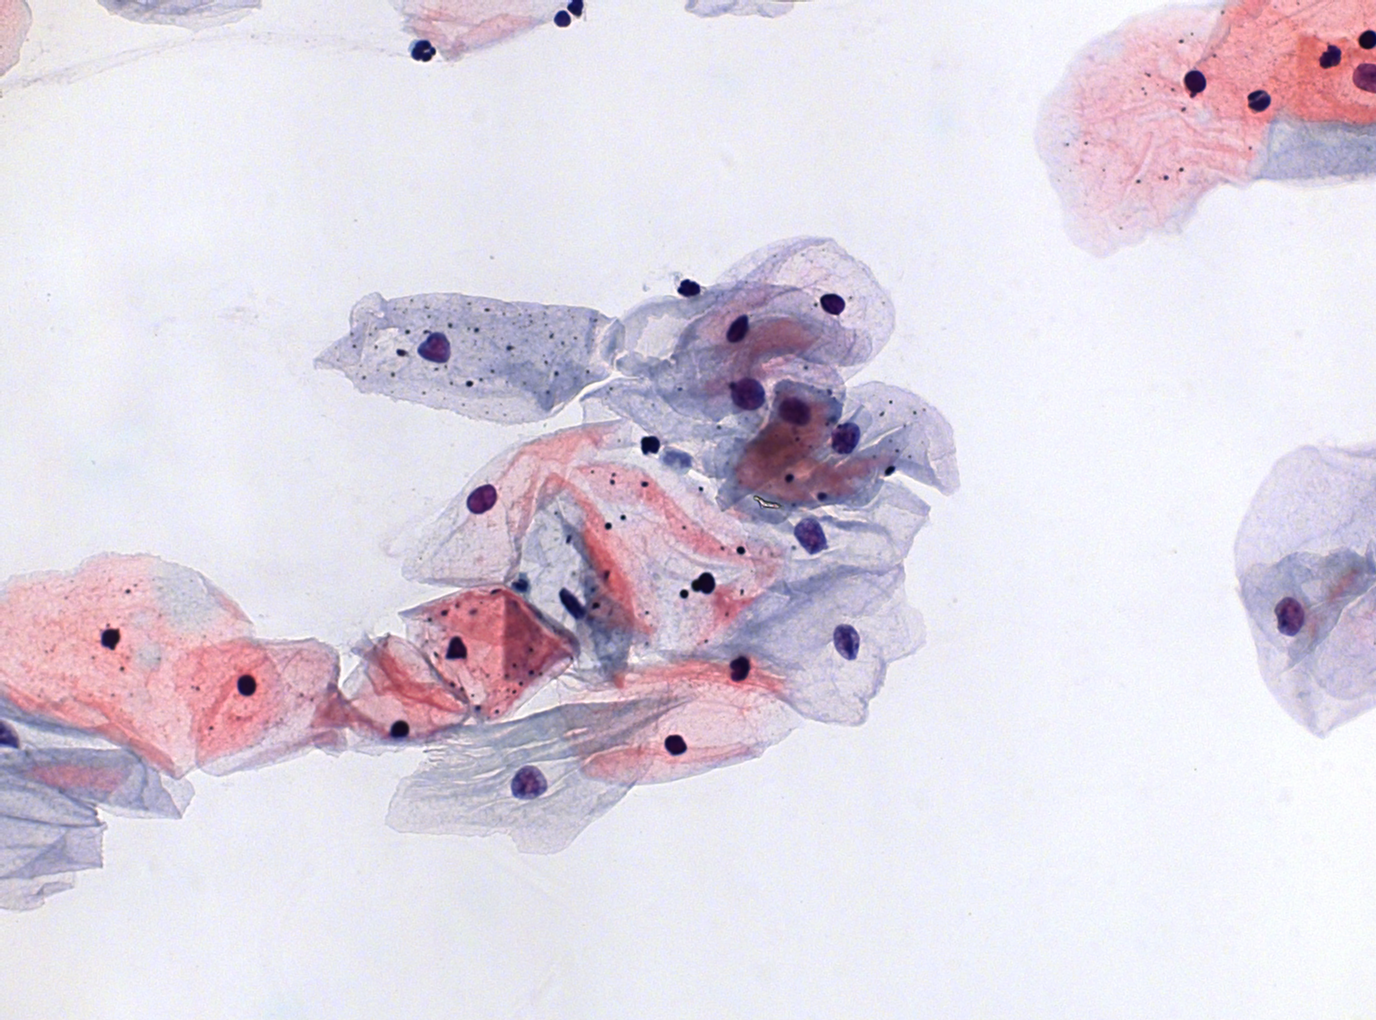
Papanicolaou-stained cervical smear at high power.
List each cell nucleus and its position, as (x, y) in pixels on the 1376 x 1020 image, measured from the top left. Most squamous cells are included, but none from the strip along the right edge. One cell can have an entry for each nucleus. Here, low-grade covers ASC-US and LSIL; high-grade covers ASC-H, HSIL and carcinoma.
Negative (NILM): (1194, 79); (1261, 96); (833, 303); (739, 327); (437, 344); (751, 394); (797, 413); (846, 435); (484, 498); (809, 534); (708, 583); (577, 607); (112, 638); (851, 645); (460, 649); (741, 670); (250, 684); (402, 727); (6, 735); (679, 744); (530, 781)
Listed nuclei by grade: 21 NILM.
Highest grade among these cells: NILM.